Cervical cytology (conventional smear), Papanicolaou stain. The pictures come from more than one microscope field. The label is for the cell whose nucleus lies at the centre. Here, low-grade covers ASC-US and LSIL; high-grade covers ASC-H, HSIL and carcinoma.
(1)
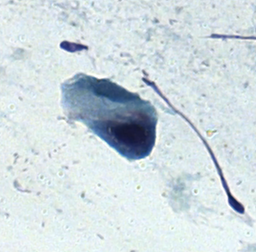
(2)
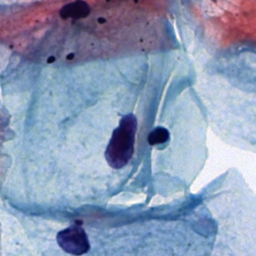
{"image_1": "NILM", "image_2": "NILM"}